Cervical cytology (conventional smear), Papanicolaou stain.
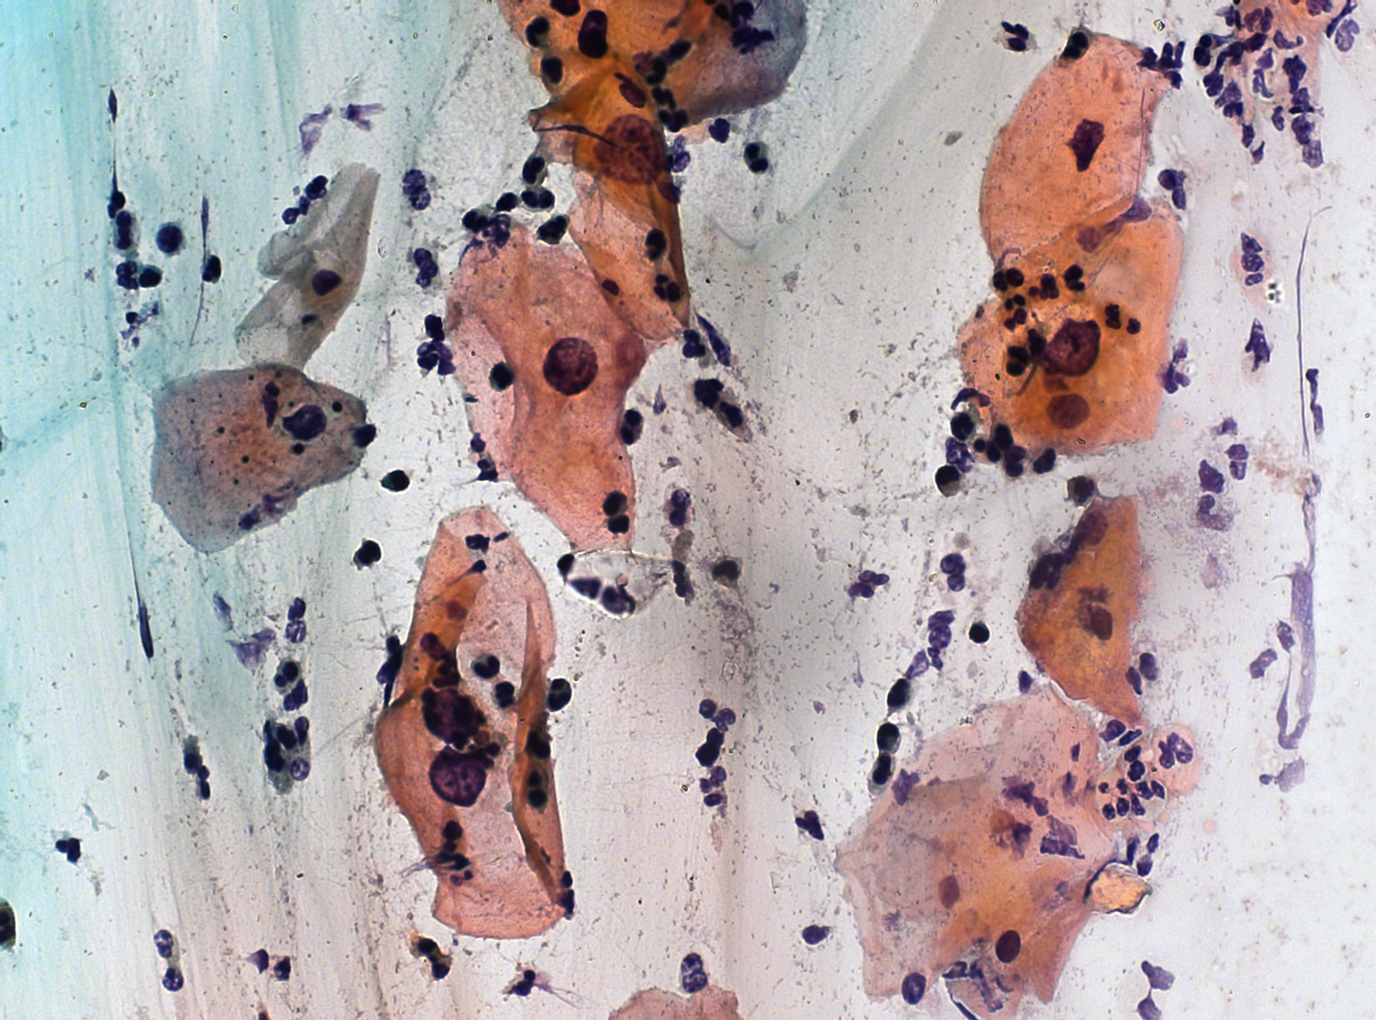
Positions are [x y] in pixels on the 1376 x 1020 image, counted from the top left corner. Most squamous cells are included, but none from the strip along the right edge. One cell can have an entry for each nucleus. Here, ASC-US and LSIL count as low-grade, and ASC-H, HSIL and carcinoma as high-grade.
Atypical or low-grade squamous change (ASC-US or LSIL): [596 30]; [1087 138]; [630 148]; [1074 350]; [572 361]; [307 425]; [453 712]; [462 773]
Negative (NILM): [327 278]; [1068 413]; [1092 527]; [1102 621]; [947 891]; [1010 946]
Most severe finding listed: atypical or low-grade squamous change (ASC-US or LSIL).